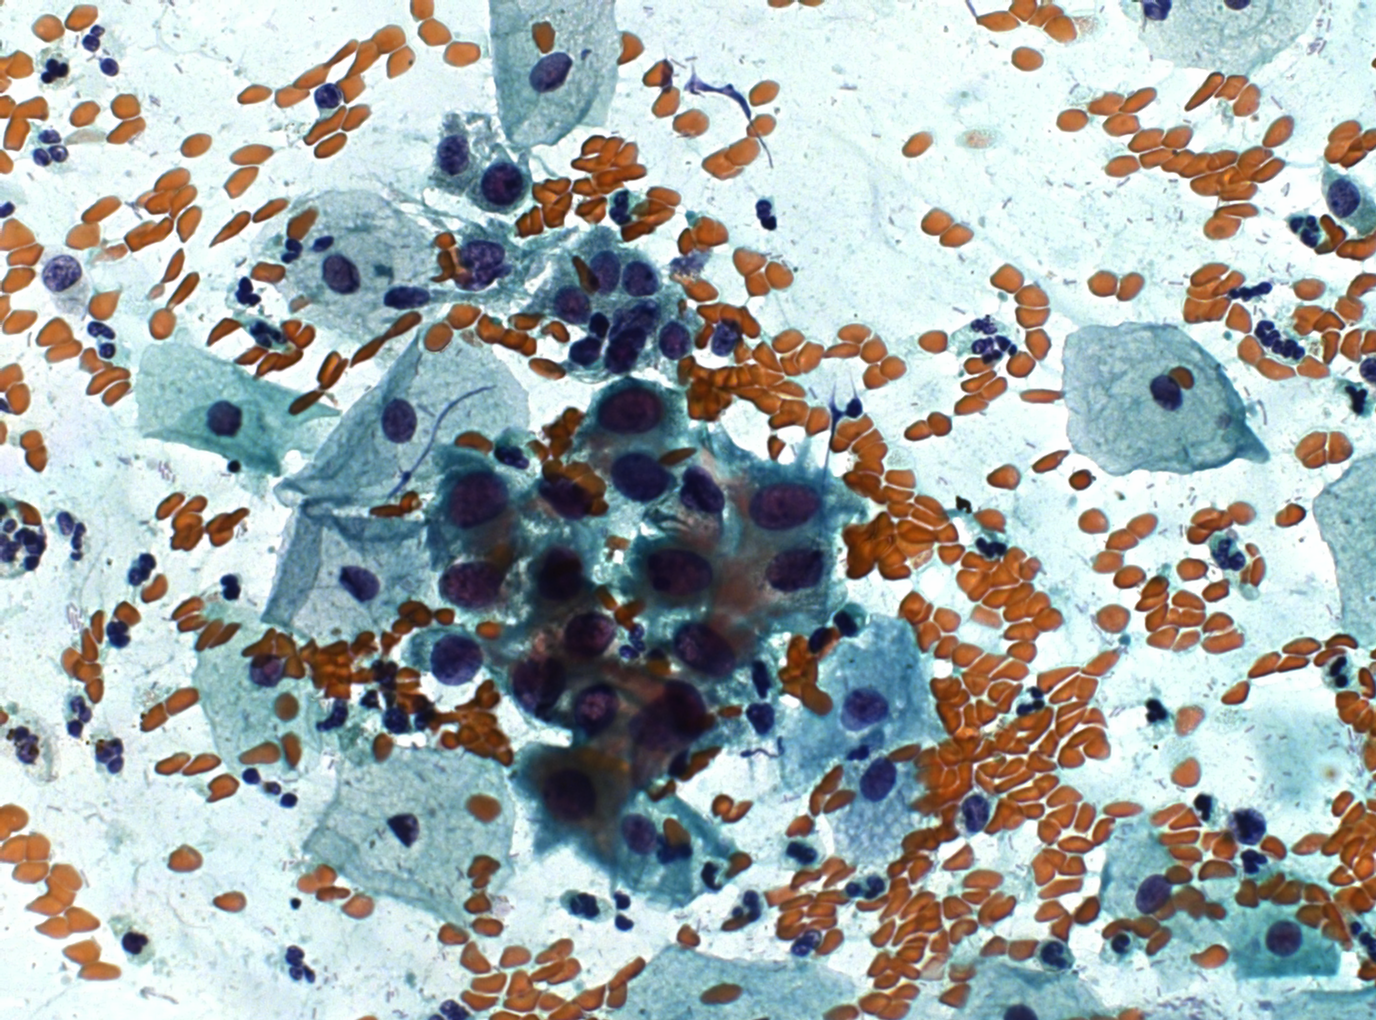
Papanicolaou-stained cervical smear at high power.
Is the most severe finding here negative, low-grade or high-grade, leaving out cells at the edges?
High-grade range, ASC-H to squamous cell carcinoma.
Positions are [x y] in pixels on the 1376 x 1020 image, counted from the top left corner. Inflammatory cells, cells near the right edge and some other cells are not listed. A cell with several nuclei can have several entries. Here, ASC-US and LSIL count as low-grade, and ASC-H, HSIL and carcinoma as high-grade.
High-grade squamous abnormality (ASC-H, HSIL or carcinoma): [629 413]; [639 469]; [567 490]; [479 493]; [709 493]; [783 505]; [790 559]; [560 569]; [685 570]; [469 574]; [587 633]; [469 649]; [708 653]; [538 679]; [593 707]; [670 723]; [568 793]
Negative (NILM): [548 66]; [453 149]; [505 179]; [478 254]; [607 264]; [343 270]; [54 273]; [647 274]; [572 306]; [673 330]; [1173 394]; [220 414]; [394 420]; [358 578]; [273 669]; [865 707]; [884 778]; [405 828]; [643 834]; [1157 895]; [1023 1017]
Listed nuclei by grade: 21 NILM and 17 high-grade.